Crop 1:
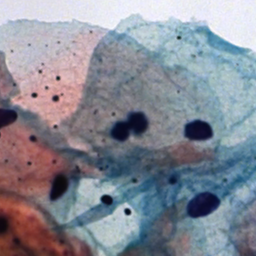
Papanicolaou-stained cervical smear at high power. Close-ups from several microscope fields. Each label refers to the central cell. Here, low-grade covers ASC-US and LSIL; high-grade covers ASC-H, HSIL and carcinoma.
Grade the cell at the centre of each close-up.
Seen here: NILM.
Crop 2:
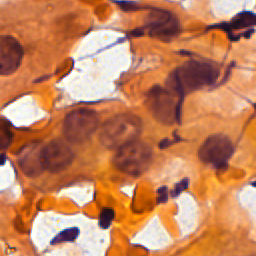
Classified as NILM.
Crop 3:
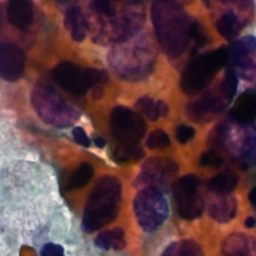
Seen here: high-grade (ASC-H or worse).
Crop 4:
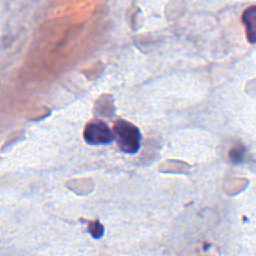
NILM.
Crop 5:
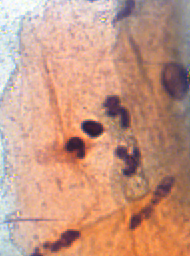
NILM.